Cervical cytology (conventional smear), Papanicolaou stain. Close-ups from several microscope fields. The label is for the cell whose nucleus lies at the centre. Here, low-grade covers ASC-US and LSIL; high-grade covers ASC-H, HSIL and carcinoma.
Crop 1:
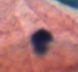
Interpretation: negative for intraepithelial lesion or malignancy (NILM).
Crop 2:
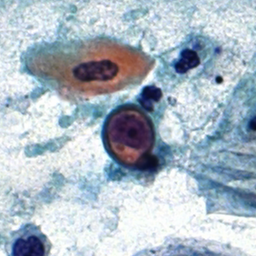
High-grade squamous abnormality (ASC-H, HSIL or carcinoma).
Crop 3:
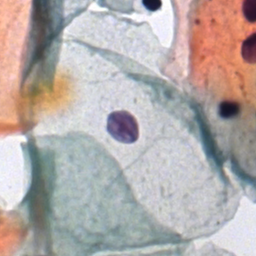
Classified as negative for intraepithelial lesion or malignancy (NILM).
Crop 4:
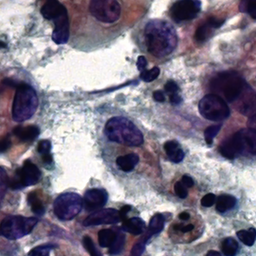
Read as atypical or low-grade squamous change (ASC-US or LSIL).
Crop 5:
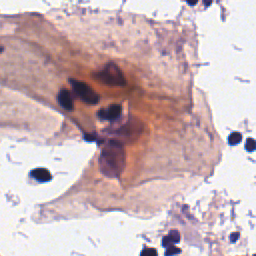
Classified as negative for intraepithelial lesion or malignancy (NILM).
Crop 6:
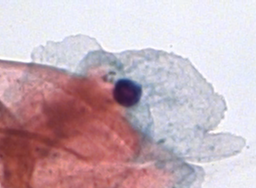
Seen here: negative for intraepithelial lesion or malignancy (NILM).
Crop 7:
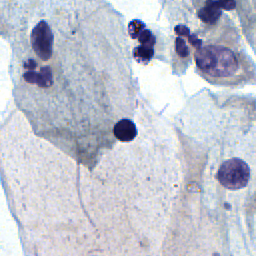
Seen here: negative for intraepithelial lesion or malignancy (NILM).
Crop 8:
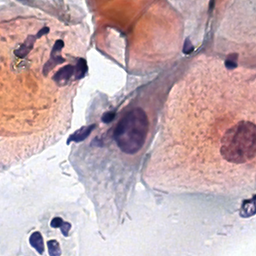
Negative for intraepithelial lesion or malignancy (NILM).